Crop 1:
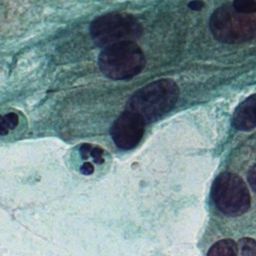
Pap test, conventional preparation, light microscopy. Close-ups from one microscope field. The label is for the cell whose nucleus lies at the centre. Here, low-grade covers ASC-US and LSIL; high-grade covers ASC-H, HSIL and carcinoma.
Interpretation: low-grade.
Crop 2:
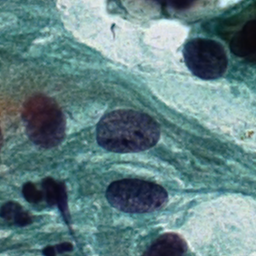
Low-grade.
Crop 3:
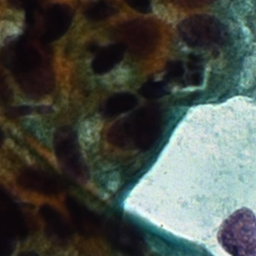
Read as high-grade range, ASC-H to squamous cell carcinoma.
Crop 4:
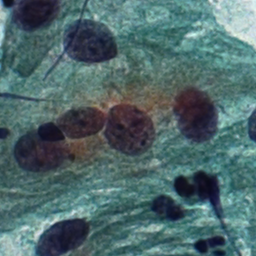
Classified as low-grade.
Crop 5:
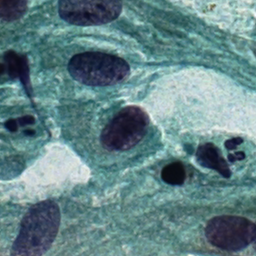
Seen here: low-grade.
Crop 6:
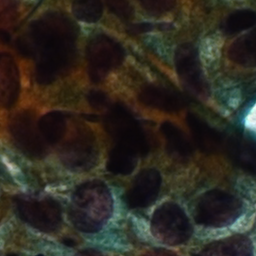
High-grade range, ASC-H to squamous cell carcinoma.